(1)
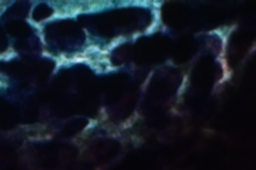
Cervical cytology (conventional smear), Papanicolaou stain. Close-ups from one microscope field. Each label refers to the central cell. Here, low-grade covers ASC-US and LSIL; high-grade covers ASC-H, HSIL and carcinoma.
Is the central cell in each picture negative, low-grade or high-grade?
Classified as high-grade (ASC-H or worse).
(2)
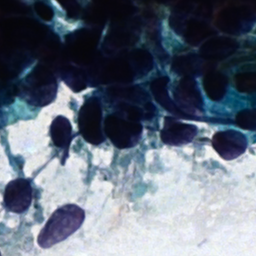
Seen here: high-grade (ASC-H or worse).
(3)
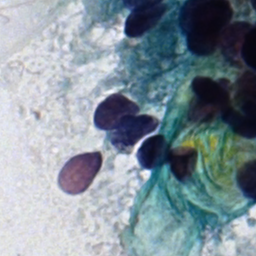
Interpretation: high-grade (ASC-H or worse).
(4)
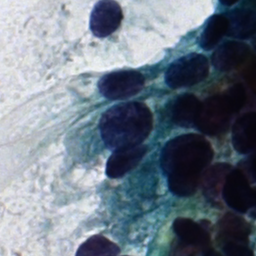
High-grade (ASC-H or worse).